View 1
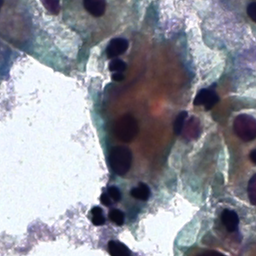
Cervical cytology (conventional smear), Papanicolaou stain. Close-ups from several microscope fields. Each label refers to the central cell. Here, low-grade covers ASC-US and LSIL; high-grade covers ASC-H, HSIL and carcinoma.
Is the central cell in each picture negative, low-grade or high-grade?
Classified as negative for intraepithelial lesion or malignancy (NILM).
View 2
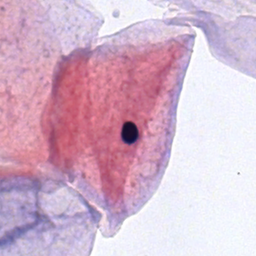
Read as negative for intraepithelial lesion or malignancy (NILM).
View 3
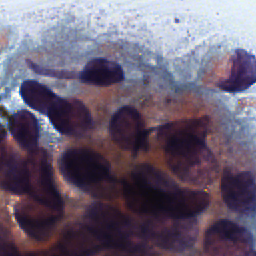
Classified as high-grade.
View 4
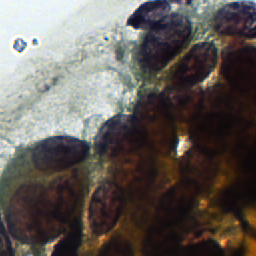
High-grade.
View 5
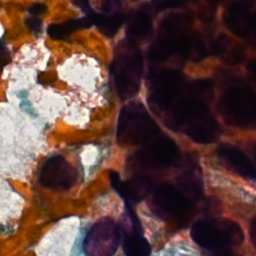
Seen here: high-grade.
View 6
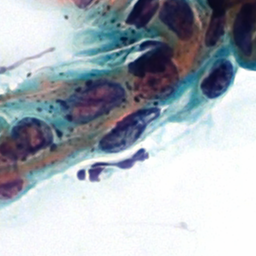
High-grade.